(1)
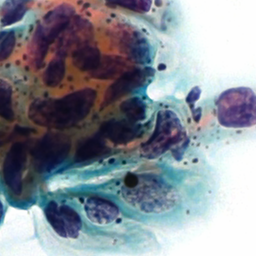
Papanicolaou-stained cervical smear at high power.
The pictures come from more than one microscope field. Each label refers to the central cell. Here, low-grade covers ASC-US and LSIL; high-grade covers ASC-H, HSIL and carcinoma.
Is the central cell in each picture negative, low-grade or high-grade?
Classified as high-grade range, ASC-H to squamous cell carcinoma.
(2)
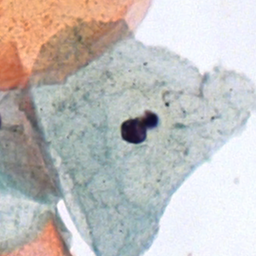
Read as negative (NILM).
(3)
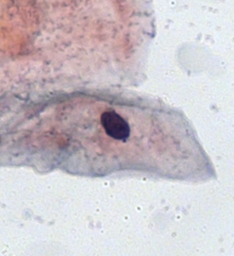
Read as negative (NILM).
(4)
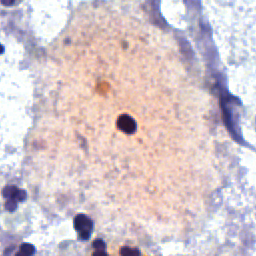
Classified as negative (NILM).